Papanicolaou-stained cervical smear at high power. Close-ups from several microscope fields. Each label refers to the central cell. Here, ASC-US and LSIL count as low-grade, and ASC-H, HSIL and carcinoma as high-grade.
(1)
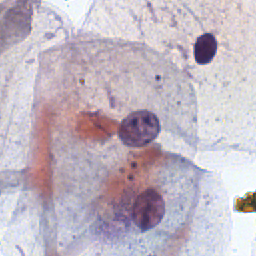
Grade: NILM
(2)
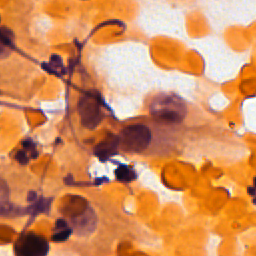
Grade: NILM